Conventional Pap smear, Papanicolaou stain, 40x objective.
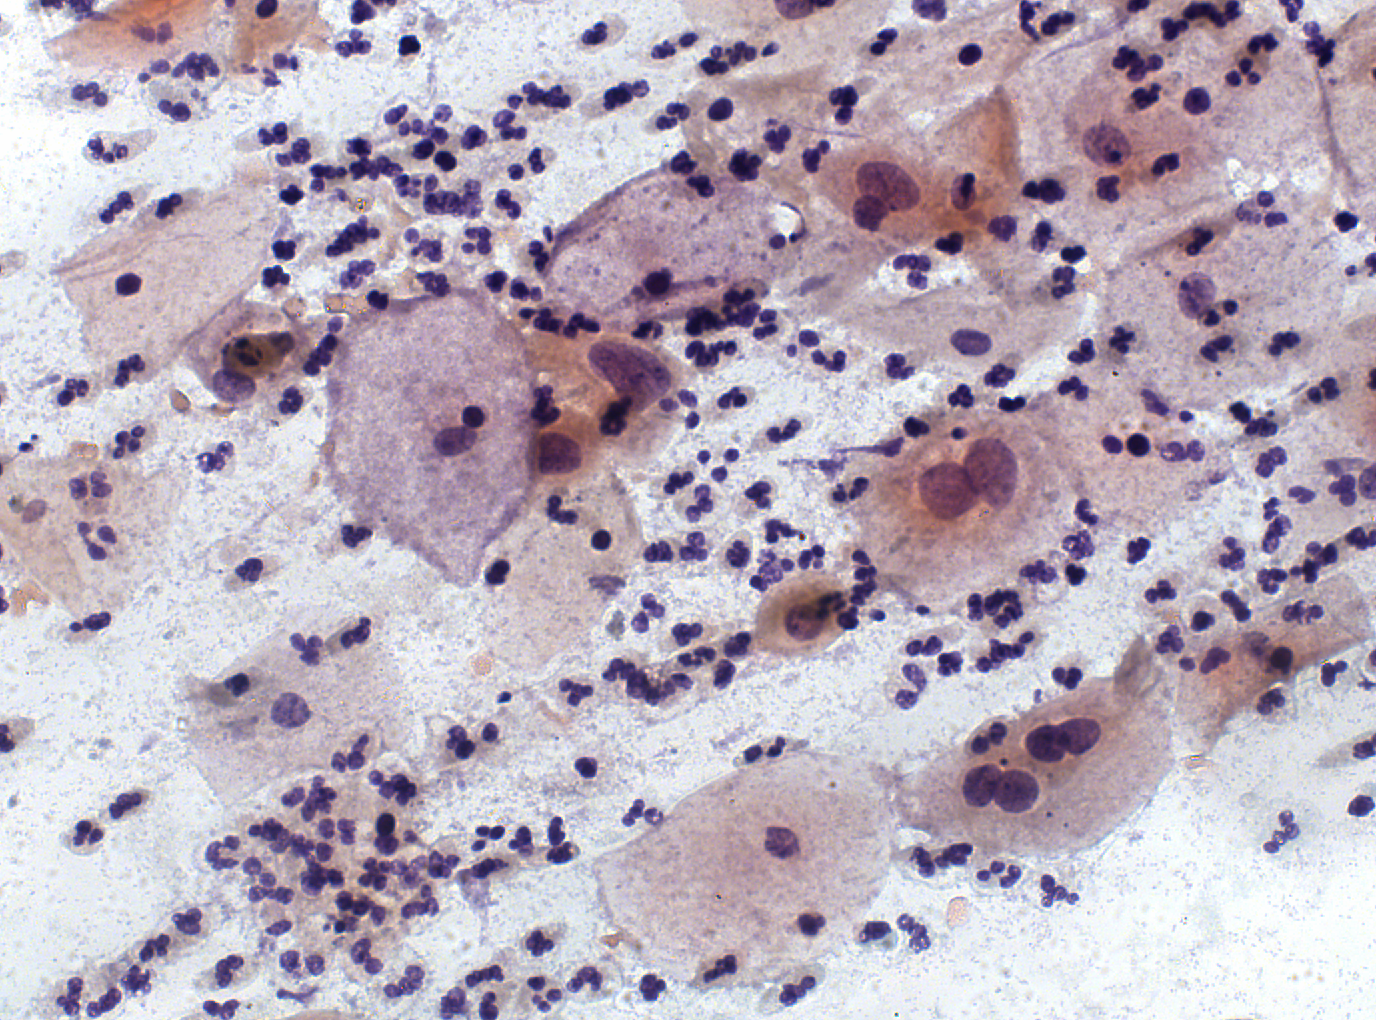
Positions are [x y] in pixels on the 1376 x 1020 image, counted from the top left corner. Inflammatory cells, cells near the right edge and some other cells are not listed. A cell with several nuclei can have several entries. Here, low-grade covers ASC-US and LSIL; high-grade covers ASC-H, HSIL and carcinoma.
NILM at [265 2]
NILM at [978 49]
NILM at [1198 100]
NILM at [722 113]
NILM at [1104 140]
Low-grade at [883 179]
NILM at [964 190]
NILM at [664 278]
NILM at [133 279]
NILM at [1203 303]
NILM at [979 337]
Low-grade at [633 375]
NILM at [247 380]
NILM at [449 438]
NILM at [1137 444]
Low-grade at [564 445]
Low-grade at [984 483]
Low-grade at [940 489]
NILM at [603 534]
NILM at [802 627]
NILM at [284 713]
Low-grade at [1073 732]
Low-grade at [1058 735]
Low-grade at [988 782]
Low-grade at [1022 787]
NILM at [784 849]
Most severe finding listed: low-grade (ASC-US or LSIL).